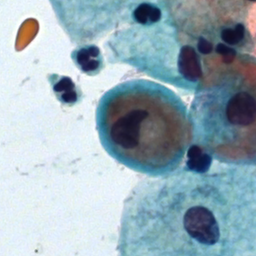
Conventional Pap smear, Papanicolaou stain, 40x objective.
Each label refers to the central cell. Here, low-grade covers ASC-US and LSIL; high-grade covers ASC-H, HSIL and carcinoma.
Grade: low-grade